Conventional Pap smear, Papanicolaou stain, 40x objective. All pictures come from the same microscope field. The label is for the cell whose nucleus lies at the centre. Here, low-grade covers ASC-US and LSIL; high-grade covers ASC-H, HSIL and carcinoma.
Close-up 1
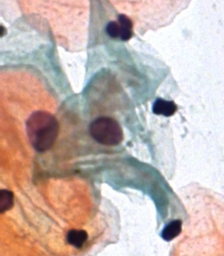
Interpretation: negative (NILM).
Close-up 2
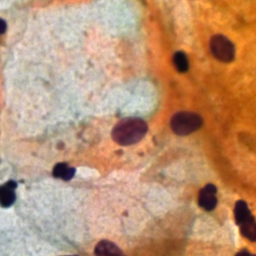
Read as negative (NILM).